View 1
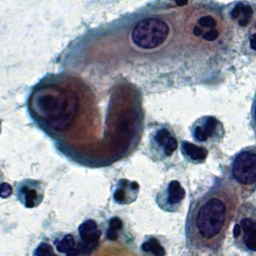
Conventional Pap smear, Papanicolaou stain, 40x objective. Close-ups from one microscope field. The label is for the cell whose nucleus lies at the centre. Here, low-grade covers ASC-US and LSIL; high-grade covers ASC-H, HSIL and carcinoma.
{"grade": "high-grade"}
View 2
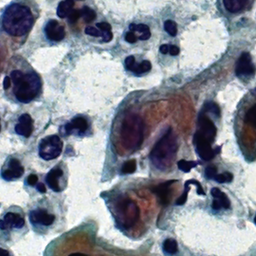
{"grade": "high-grade"}
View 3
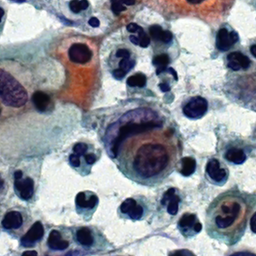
{"grade": "high-grade"}
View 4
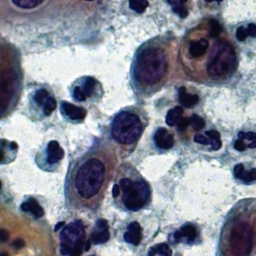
{"grade": "high-grade"}
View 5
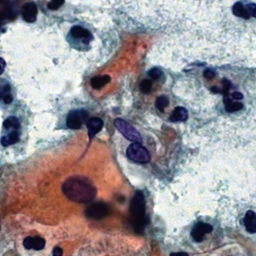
{"grade": "high-grade"}